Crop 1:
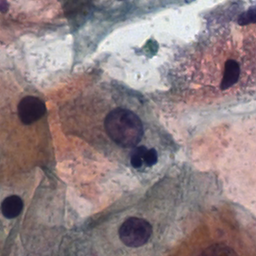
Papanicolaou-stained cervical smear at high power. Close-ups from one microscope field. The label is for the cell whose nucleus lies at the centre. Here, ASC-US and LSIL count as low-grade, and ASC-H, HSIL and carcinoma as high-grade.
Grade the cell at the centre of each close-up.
Atypical or low-grade squamous change (ASC-US or LSIL).
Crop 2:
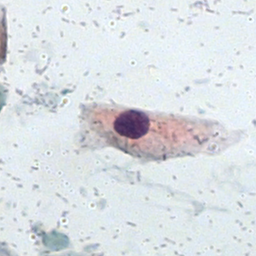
Interpretation: negative (NILM).
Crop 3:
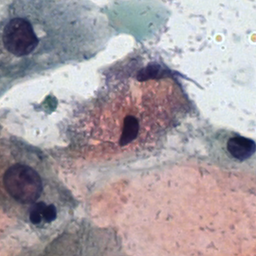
Seen here: negative (NILM).
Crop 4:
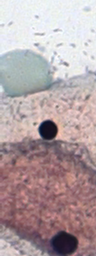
Negative (NILM).
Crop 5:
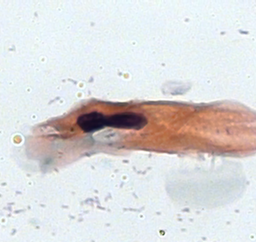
Seen here: atypical or low-grade squamous change (ASC-US or LSIL).